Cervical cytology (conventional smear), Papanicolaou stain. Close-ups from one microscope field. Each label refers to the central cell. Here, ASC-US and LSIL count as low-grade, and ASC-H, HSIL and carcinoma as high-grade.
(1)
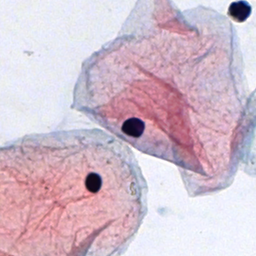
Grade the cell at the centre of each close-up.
Seen here: negative for intraepithelial lesion or malignancy (NILM).
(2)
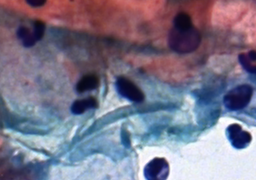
Negative for intraepithelial lesion or malignancy (NILM).
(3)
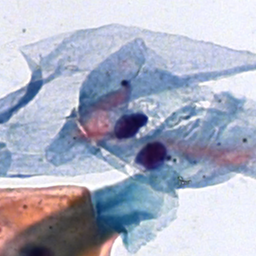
Classified as negative for intraepithelial lesion or malignancy (NILM).
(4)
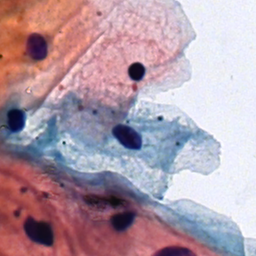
Interpretation: negative for intraepithelial lesion or malignancy (NILM).